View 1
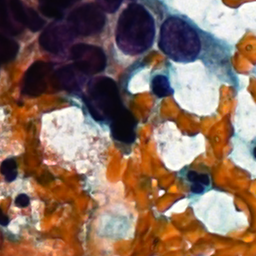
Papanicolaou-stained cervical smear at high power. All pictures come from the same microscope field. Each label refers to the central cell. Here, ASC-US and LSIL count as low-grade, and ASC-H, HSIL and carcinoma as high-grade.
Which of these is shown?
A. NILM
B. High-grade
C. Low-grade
B. High-grade
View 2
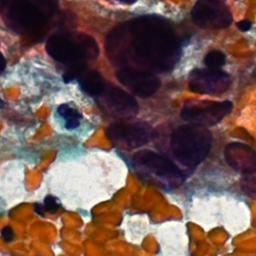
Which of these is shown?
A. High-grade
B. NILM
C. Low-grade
A. High-grade
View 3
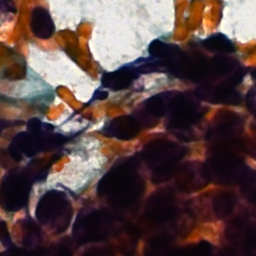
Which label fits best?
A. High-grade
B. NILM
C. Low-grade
A. High-grade